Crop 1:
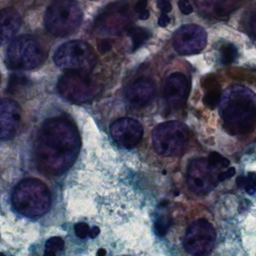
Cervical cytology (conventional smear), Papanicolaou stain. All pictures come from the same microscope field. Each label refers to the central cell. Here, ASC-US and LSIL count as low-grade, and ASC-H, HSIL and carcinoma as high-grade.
Grade: high-grade squamous abnormality (ASC-H, HSIL or carcinoma)
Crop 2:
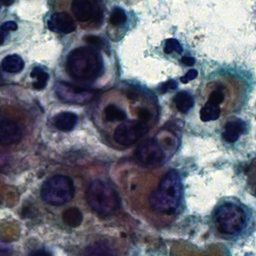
Grade: high-grade squamous abnormality (ASC-H, HSIL or carcinoma)
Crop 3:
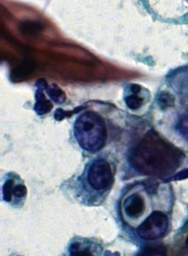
Grade: high-grade squamous abnormality (ASC-H, HSIL or carcinoma)
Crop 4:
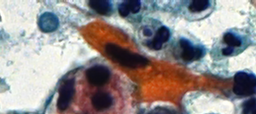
Grade: high-grade squamous abnormality (ASC-H, HSIL or carcinoma)
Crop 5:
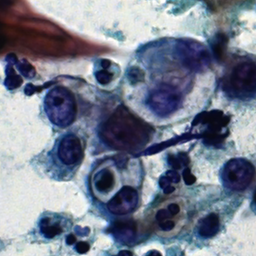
Grade: high-grade squamous abnormality (ASC-H, HSIL or carcinoma)
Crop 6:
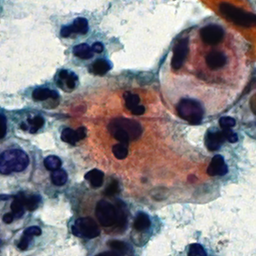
Grade: low-grade (ASC-US or LSIL)
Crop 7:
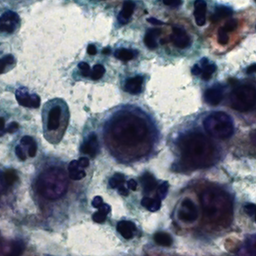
Grade: high-grade squamous abnormality (ASC-H, HSIL or carcinoma)
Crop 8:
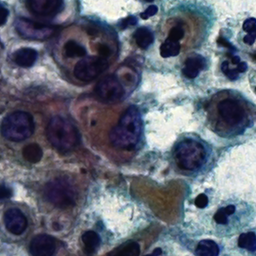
Grade: high-grade squamous abnormality (ASC-H, HSIL or carcinoma)